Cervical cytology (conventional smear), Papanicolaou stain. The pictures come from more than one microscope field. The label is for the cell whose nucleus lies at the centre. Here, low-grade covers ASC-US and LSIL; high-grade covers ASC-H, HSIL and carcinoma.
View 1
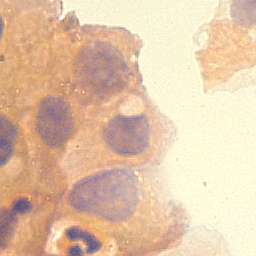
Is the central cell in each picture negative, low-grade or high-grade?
Seen here: low-grade (ASC-US or LSIL).
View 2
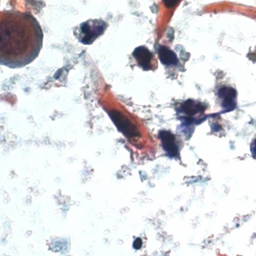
Read as high-grade.
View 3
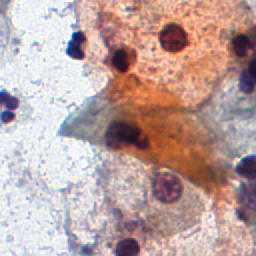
Classified as negative (NILM).
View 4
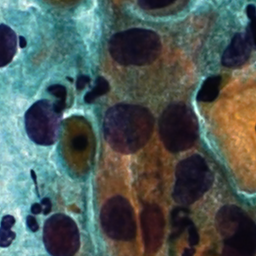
Interpretation: high-grade.
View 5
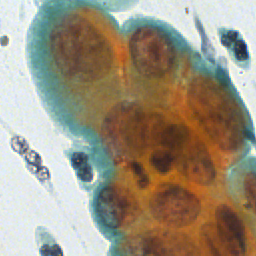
Read as high-grade.